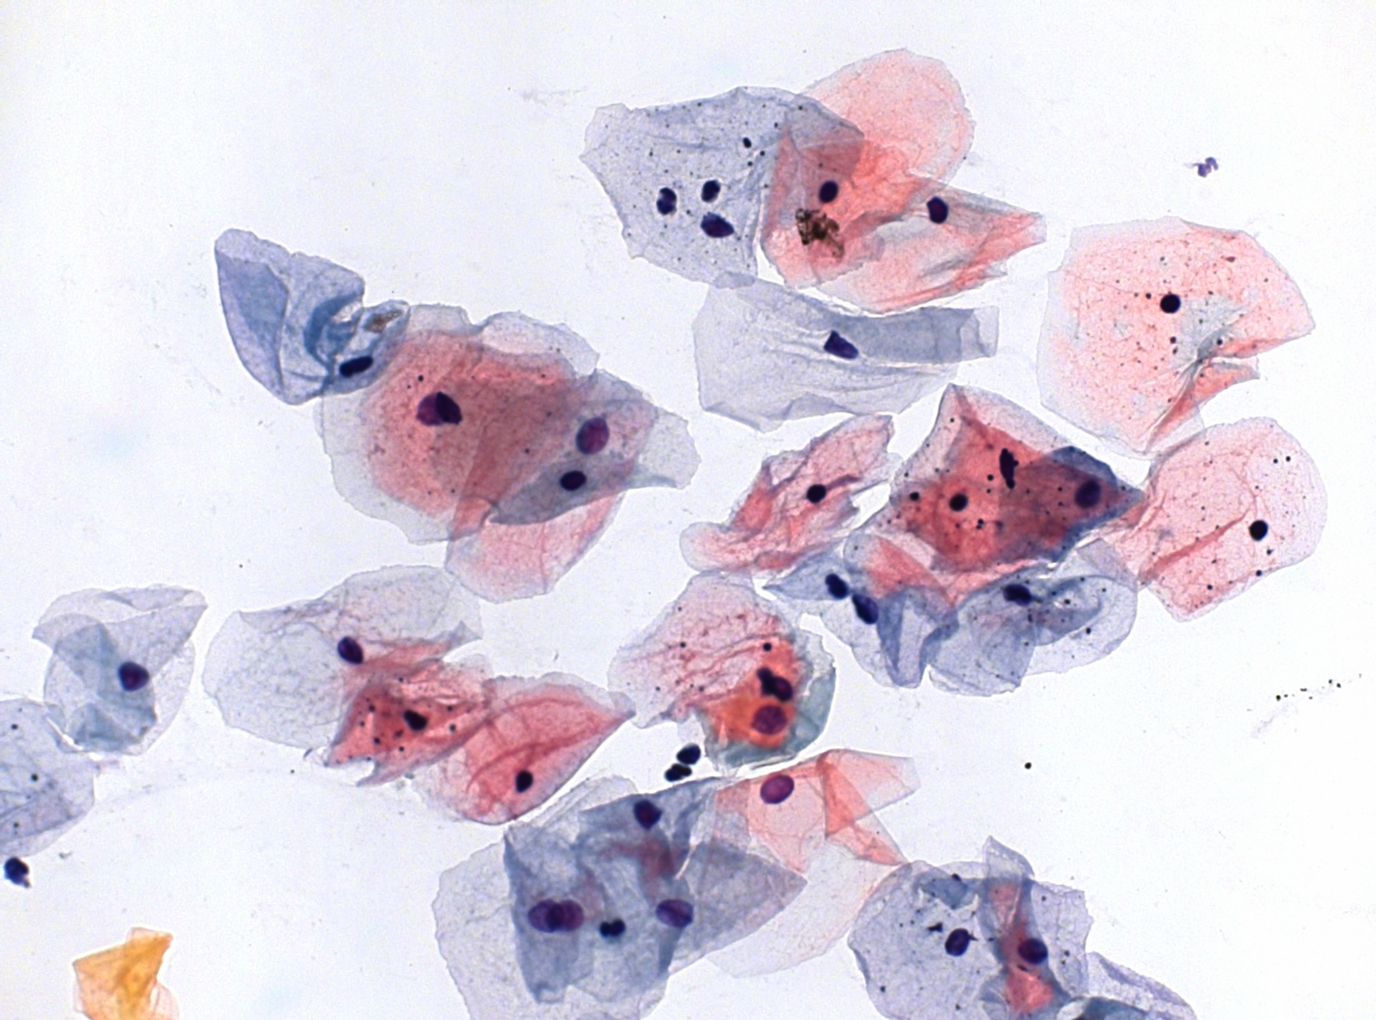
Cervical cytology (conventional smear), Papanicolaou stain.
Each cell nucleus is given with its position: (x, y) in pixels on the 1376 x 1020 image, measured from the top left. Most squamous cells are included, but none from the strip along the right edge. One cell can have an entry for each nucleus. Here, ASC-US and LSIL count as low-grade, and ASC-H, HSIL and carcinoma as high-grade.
- (828, 189): NILM
- (940, 204): NILM
- (721, 224): NILM
- (1172, 302): NILM
- (844, 347): NILM
- (355, 370): NILM
- (432, 408): NILM
- (449, 408): NILM
- (595, 431): NILM
- (1010, 465): NILM
- (572, 482): NILM
- (1097, 490): NILM
- (818, 493): NILM
- (958, 501): NILM
- (1259, 526): NILM
- (840, 585): NILM
- (1020, 592): NILM
- (866, 605): NILM
- (352, 650): NILM
- (137, 672): NILM
- (782, 684): NILM
- (770, 717): NILM
- (417, 721): NILM
- (527, 782): NILM
- (778, 786): NILM
- (648, 812): NILM
- (570, 914): NILM
- (683, 914): NILM
- (547, 917): NILM
- (960, 940): NILM
- (1037, 949): NILM
Highest grade among these cells: negative (NILM).